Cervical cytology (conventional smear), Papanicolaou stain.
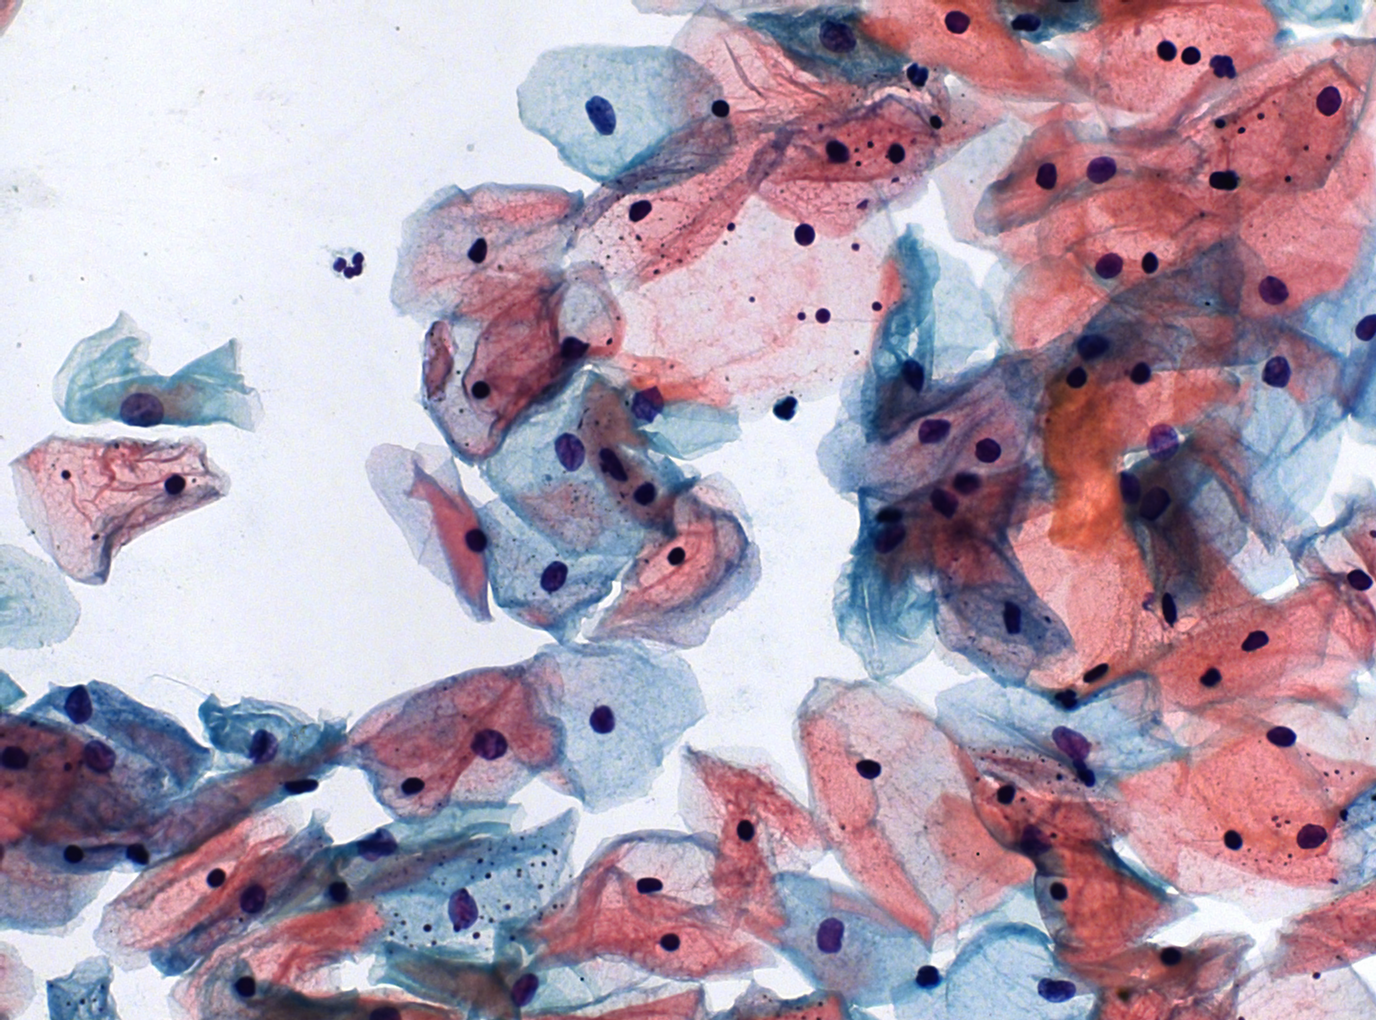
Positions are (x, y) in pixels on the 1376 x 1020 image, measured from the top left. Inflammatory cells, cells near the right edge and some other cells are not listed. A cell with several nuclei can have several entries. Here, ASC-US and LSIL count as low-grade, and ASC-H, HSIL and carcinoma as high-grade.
- (1029, 16): NILM
- (959, 26): NILM
- (842, 32): NILM
- (1170, 52): NILM
- (1196, 57): NILM
- (716, 106): NILM
- (601, 109): NILM
- (836, 149): NILM
- (893, 152): NILM
- (1104, 164): NILM
- (1049, 173): NILM
- (1223, 179): NILM
- (636, 211): NILM
- (804, 233): NILM
- (484, 247): NILM
- (1101, 265): NILM
- (1151, 266): NILM
- (1270, 289): NILM
- (824, 314): NILM
- (1096, 343): NILM
- (573, 347): NILM
- (1274, 366): NILM
- (910, 367): NILM
- (1072, 373): NILM
- (1140, 375): NILM
- (479, 387): NILM
- (144, 395): NILM
- (650, 403): NILM
- (931, 427): NILM
- (1162, 443): NILM
- (992, 445): NILM
- (580, 450): NILM
- (616, 463): NILM
- (968, 478): NILM
- (174, 482): NILM
- (1129, 487): NILM
- (644, 494): NILM
- (946, 500): NILM
- (1152, 503): NILM
- (893, 514): NILM
- (891, 534): NILM
- (476, 540): NILM
- (678, 555): NILM
- (548, 575): NILM
- (1168, 604): NILM
- (1013, 615): NILM
- (1254, 641): NILM
- (1099, 669): NILM
- (1211, 678): NILM
- (83, 699): NILM
- (603, 717): NILM
- (1276, 733): NILM
- (1072, 737): NILM
- (262, 743): NILM
- (493, 743): NILM
- (100, 748): NILM
- (6, 755): NILM
- (870, 768): NILM
- (301, 784): NILM
- (412, 787): NILM
- (1010, 788): NILM
- (740, 827): NILM
- (1237, 838): NILM
- (1037, 839): NILM
- (373, 846): NILM
- (71, 852): NILM
- (143, 852): NILM
- (211, 873): NILM
- (652, 880): NILM
- (1058, 894): NILM
- (250, 897): NILM
- (463, 907): NILM
- (836, 933): NILM
- (670, 942): NILM
- (1171, 956): NILM
- (530, 979): NILM
- (247, 980): NILM
- (1052, 990): NILM
- (387, 1014): NILM
Highest grade among these cells: negative (NILM).